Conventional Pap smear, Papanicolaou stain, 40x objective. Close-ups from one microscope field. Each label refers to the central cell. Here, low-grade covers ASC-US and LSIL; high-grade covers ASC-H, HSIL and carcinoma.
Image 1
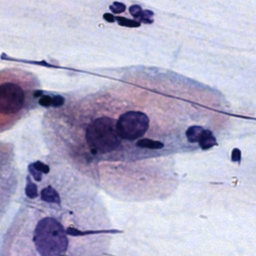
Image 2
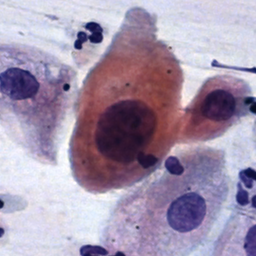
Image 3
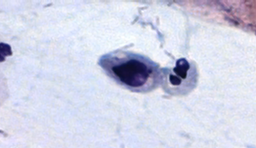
Image 1: NILM
Image 2: low-grade range, ASC-US to LSIL
Image 3: NILM